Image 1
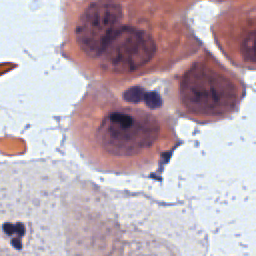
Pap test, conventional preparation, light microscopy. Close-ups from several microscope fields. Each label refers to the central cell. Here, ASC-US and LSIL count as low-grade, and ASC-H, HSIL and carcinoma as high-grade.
Interpretation: high-grade range, ASC-H to squamous cell carcinoma.
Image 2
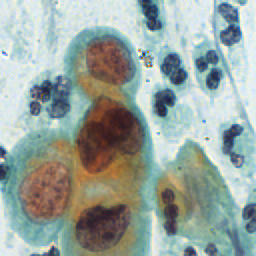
High-grade range, ASC-H to squamous cell carcinoma.